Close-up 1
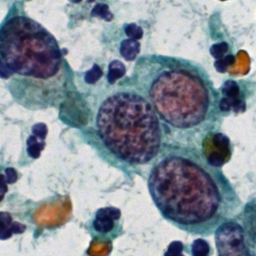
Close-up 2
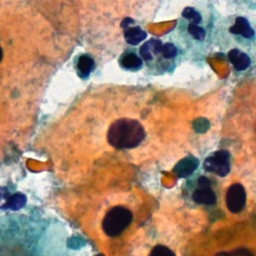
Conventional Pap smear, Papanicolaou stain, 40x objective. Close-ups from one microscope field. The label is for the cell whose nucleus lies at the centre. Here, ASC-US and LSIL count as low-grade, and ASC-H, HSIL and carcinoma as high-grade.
Close-up 1: high-grade
Close-up 2: low-grade range, ASC-US to LSIL